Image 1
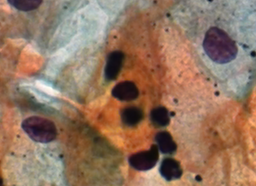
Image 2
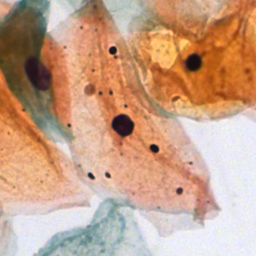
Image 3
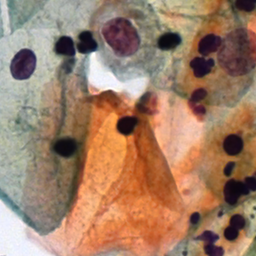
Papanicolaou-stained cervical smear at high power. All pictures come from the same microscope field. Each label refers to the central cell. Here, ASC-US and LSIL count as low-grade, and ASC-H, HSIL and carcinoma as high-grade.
Image 1: negative for intraepithelial lesion or malignancy (NILM)
Image 2: negative for intraepithelial lesion or malignancy (NILM)
Image 3: negative for intraepithelial lesion or malignancy (NILM)